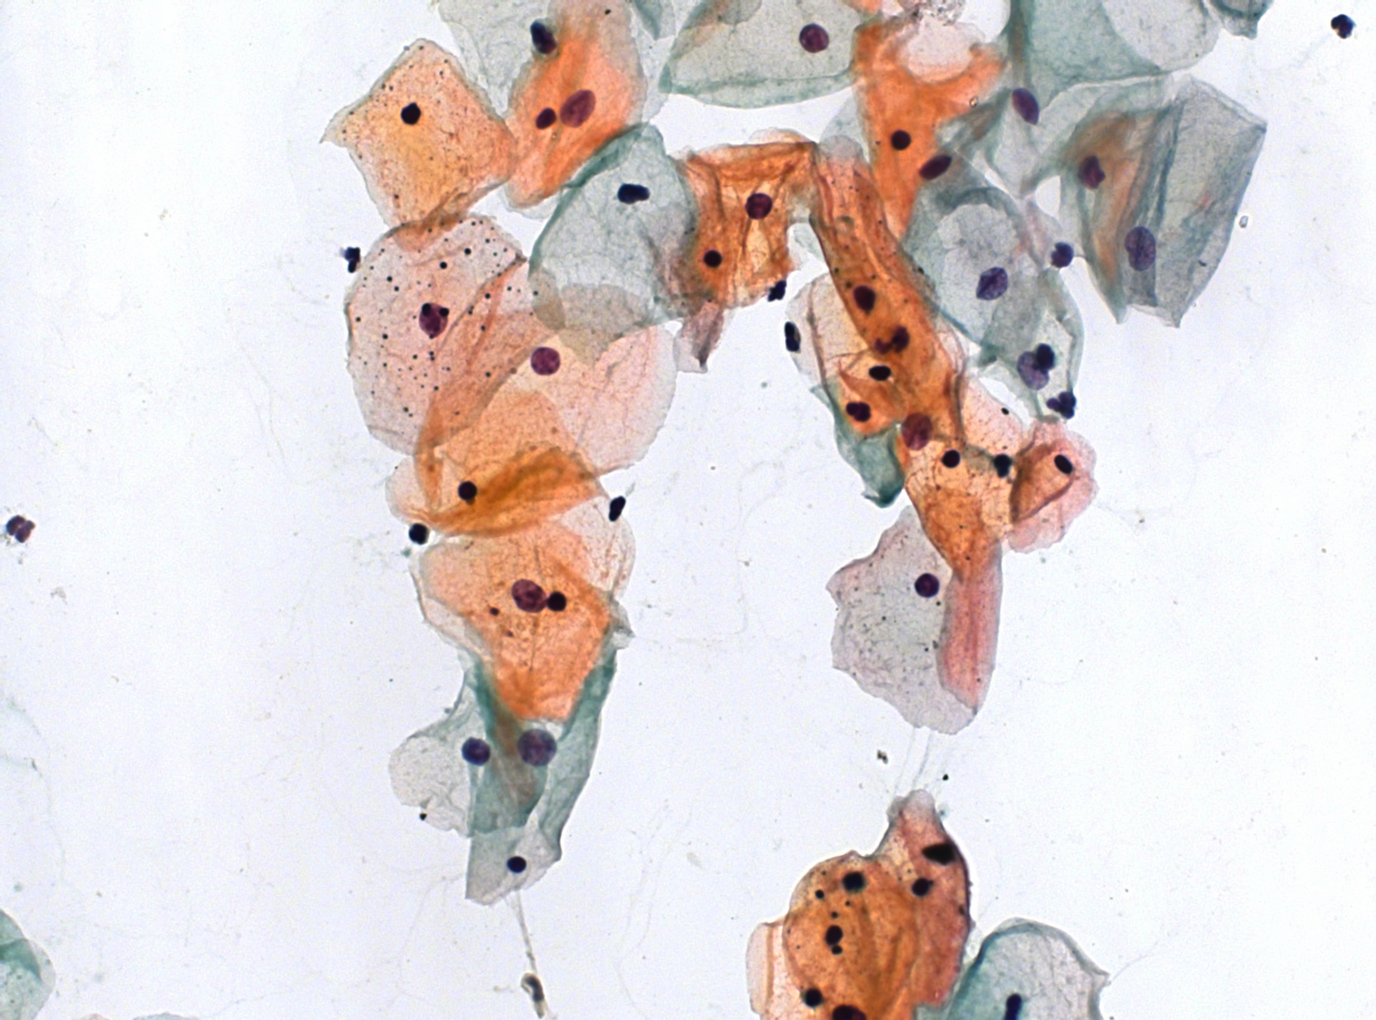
Papanicolaou-stained cervical smear at high power.
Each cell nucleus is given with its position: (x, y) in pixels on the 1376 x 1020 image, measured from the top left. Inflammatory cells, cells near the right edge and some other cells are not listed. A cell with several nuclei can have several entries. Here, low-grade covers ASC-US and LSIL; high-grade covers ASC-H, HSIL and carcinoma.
- (541, 34): NILM
- (816, 36): NILM
- (1029, 102): NILM
- (579, 103): NILM
- (412, 115): NILM
- (544, 115): NILM
- (897, 136): NILM
- (1088, 170): NILM
- (937, 171): NILM
- (631, 187): NILM
- (761, 202): NILM
- (1139, 251): NILM
- (987, 279): NILM
- (865, 298): NILM
- (437, 320): NILM
- (549, 360): NILM
- (882, 372): NILM
- (1031, 372): NILM
- (948, 459): NILM
- (1069, 465): NILM
- (472, 488): NILM
- (925, 578): NILM
- (529, 592): NILM
- (561, 601): NILM
- (540, 746): NILM
- (478, 750): NILM
- (519, 860): NILM
- (922, 886): NILM
- (833, 932): NILM
- (1016, 1006): NILM
- (851, 1015): NILM
Listed nuclei by grade: 31 NILM.
Most severe finding listed: negative (NILM).